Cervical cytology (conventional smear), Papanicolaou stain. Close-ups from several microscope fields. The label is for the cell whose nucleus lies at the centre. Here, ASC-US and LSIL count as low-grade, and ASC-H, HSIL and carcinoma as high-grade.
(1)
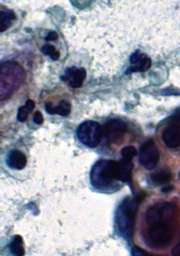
Classified as high-grade range, ASC-H to squamous cell carcinoma.
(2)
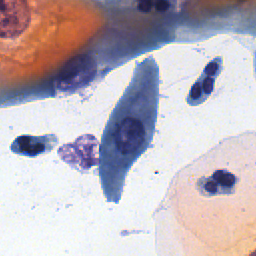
Negative for intraepithelial lesion or malignancy (NILM).
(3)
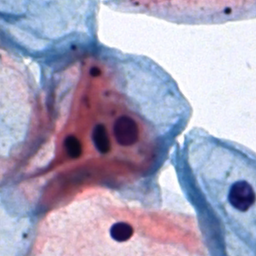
Interpretation: negative for intraepithelial lesion or malignancy (NILM).
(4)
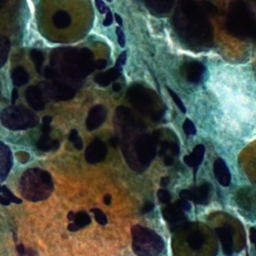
Interpretation: high-grade range, ASC-H to squamous cell carcinoma.
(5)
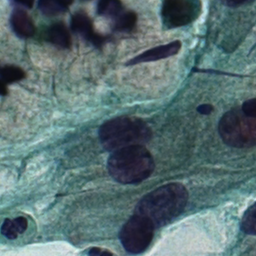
Read as low-grade range, ASC-US to LSIL.